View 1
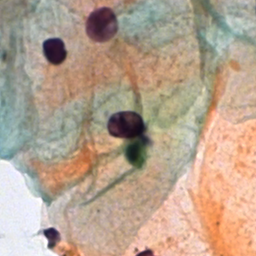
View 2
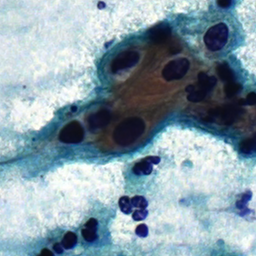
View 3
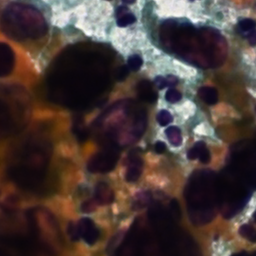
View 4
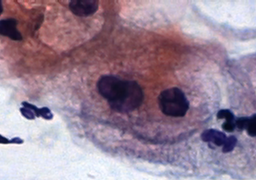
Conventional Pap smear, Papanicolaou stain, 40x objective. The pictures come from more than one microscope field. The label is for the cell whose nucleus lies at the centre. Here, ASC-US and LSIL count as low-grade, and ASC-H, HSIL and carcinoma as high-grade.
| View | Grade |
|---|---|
| 1 | negative (NILM) |
| 2 | low-grade range, ASC-US to LSIL |
| 3 | high-grade squamous abnormality (ASC-H, HSIL or carcinoma) |
| 4 | negative (NILM) |